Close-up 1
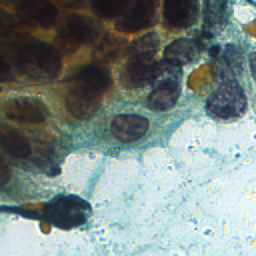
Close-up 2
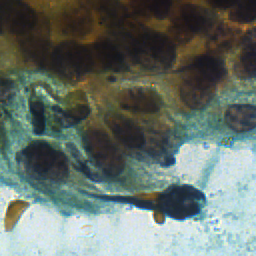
Conventional Pap smear, Papanicolaou stain, 40x objective.
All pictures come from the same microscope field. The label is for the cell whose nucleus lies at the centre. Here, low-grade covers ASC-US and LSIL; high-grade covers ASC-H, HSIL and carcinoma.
{"close-up_1": "high-grade", "close-up_2": "high-grade"}